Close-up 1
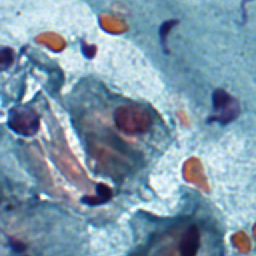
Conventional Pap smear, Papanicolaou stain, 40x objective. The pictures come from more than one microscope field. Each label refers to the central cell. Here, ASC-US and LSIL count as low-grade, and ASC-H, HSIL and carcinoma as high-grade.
Classified as negative for intraepithelial lesion or malignancy (NILM).
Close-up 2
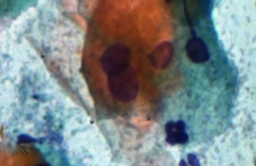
Interpretation: negative for intraepithelial lesion or malignancy (NILM).
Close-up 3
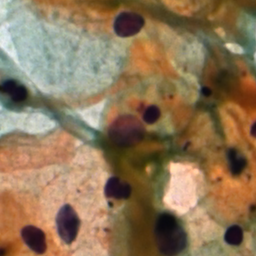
Negative for intraepithelial lesion or malignancy (NILM).
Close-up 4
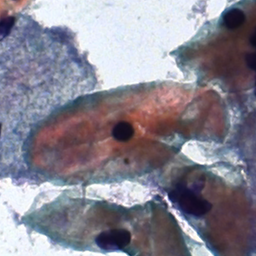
Negative for intraepithelial lesion or malignancy (NILM).
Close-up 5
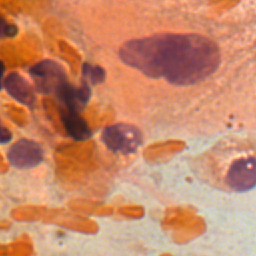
Classified as negative for intraepithelial lesion or malignancy (NILM).
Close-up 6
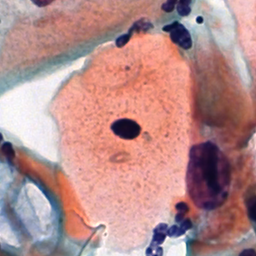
Seen here: negative for intraepithelial lesion or malignancy (NILM).